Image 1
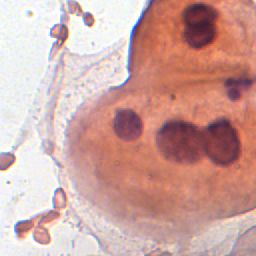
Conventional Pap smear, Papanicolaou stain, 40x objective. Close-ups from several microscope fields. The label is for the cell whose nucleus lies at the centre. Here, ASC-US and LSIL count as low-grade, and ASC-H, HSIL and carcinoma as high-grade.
Read as negative (NILM).
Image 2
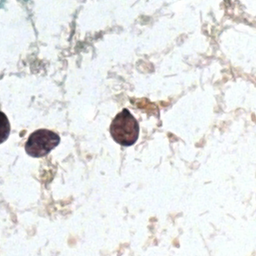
Classified as high-grade.
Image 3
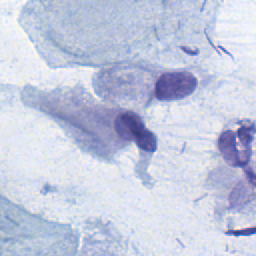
Negative (NILM).
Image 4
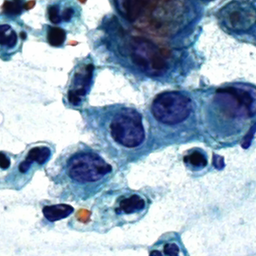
Read as high-grade.
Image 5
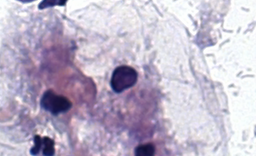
Interpretation: negative (NILM).
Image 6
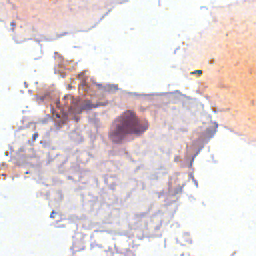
Negative (NILM).
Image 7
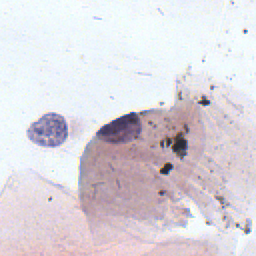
Seen here: negative (NILM).
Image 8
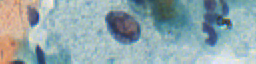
Seen here: negative (NILM).